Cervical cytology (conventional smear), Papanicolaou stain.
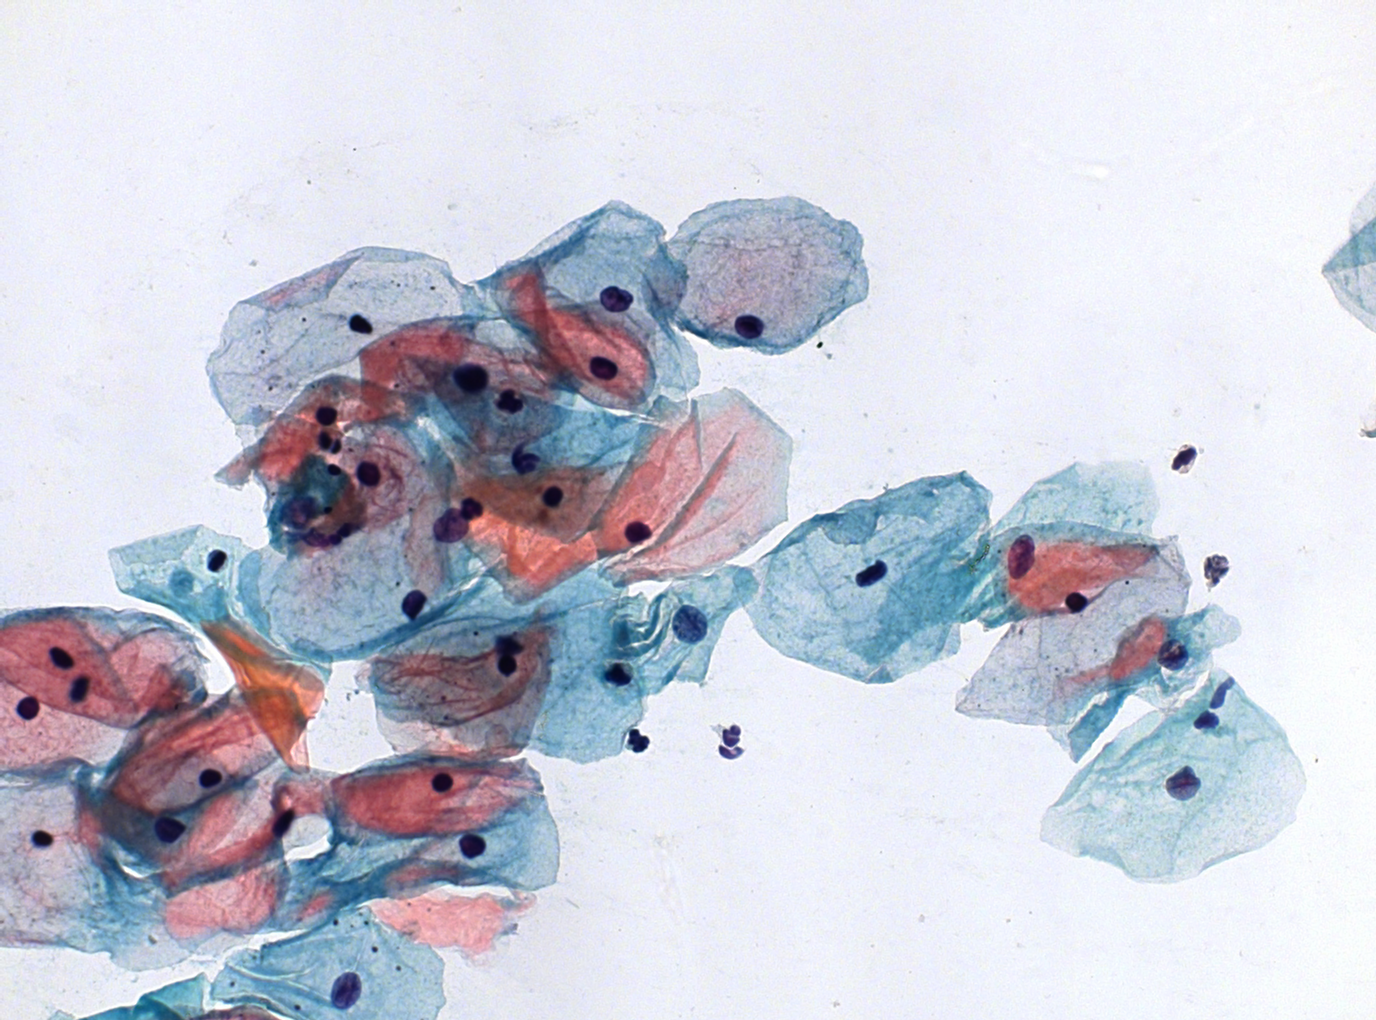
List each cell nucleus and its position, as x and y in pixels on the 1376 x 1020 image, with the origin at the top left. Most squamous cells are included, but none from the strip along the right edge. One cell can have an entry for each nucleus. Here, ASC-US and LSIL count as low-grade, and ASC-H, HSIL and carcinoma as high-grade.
NILM at x=623, y=299
NILM at x=744, y=322
NILM at x=359, y=325
NILM at x=607, y=364
NILM at x=479, y=374
NILM at x=322, y=411
NILM at x=369, y=479
NILM at x=552, y=494
NILM at x=305, y=500
NILM at x=457, y=523
NILM at x=640, y=527
NILM at x=218, y=556
NILM at x=1024, y=559
NILM at x=868, y=580
NILM at x=1078, y=605
NILM at x=415, y=607
NILM at x=685, y=625
NILM at x=1174, y=656
NILM at x=59, y=658
NILM at x=505, y=665
NILM at x=83, y=684
NILM at x=1190, y=775
NILM at x=209, y=778
NILM at x=445, y=779
NILM at x=278, y=824
NILM at x=168, y=827
NILM at x=42, y=835
NILM at x=469, y=847
Highest grade among these cells: negative (NILM).